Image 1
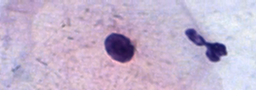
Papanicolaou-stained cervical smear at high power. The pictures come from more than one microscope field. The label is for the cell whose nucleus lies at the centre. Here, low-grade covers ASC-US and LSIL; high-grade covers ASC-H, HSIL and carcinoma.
Grade: negative for intraepithelial lesion or malignancy (NILM)
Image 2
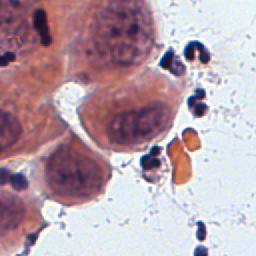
Grade: high-grade range, ASC-H to squamous cell carcinoma
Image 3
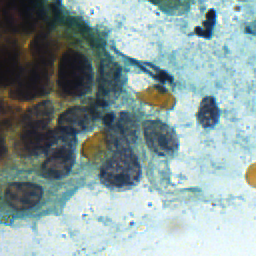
Grade: high-grade range, ASC-H to squamous cell carcinoma
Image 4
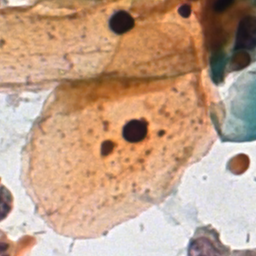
Grade: negative for intraepithelial lesion or malignancy (NILM)
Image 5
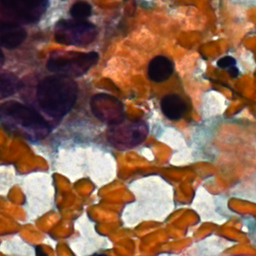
Grade: high-grade range, ASC-H to squamous cell carcinoma
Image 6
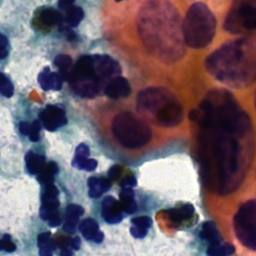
Grade: high-grade range, ASC-H to squamous cell carcinoma
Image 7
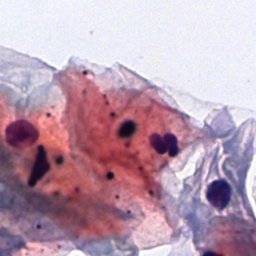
Grade: negative for intraepithelial lesion or malignancy (NILM)
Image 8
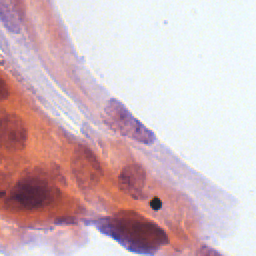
Grade: low-grade (ASC-US or LSIL)